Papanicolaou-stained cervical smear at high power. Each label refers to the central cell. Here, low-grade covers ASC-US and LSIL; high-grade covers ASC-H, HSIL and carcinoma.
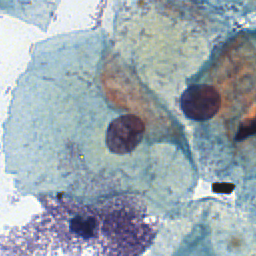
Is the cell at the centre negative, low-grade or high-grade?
Read as negative (NILM).